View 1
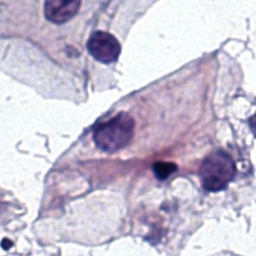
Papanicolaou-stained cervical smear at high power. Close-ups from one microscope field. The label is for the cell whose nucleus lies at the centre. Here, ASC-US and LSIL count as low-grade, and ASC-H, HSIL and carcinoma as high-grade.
Interpretation: negative (NILM).
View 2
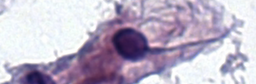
Classified as negative (NILM).
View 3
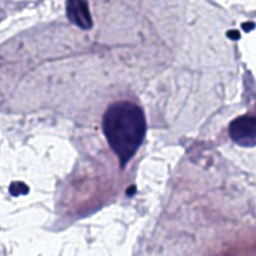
Read as low-grade range, ASC-US to LSIL.